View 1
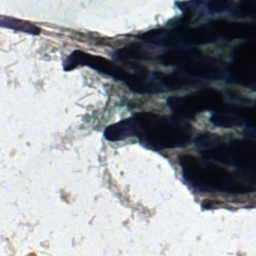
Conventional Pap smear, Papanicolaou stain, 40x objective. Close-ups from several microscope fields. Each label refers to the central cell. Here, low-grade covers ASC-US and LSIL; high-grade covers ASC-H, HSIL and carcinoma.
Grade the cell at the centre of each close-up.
Classified as high-grade.
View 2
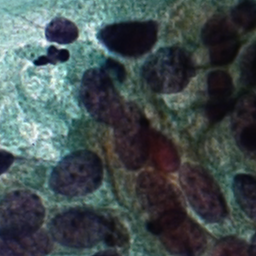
Interpretation: high-grade.
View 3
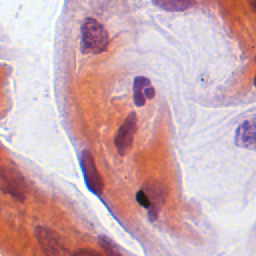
Low-grade range, ASC-US to LSIL.
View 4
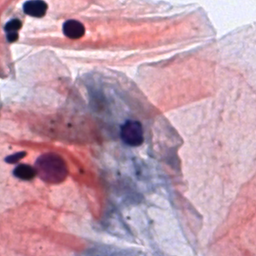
Read as NILM.
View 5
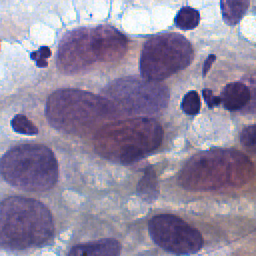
Classified as high-grade.